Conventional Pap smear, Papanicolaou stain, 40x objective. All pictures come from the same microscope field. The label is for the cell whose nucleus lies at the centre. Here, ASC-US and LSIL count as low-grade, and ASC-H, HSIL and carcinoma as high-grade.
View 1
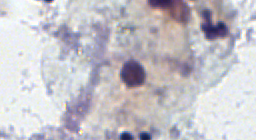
Classified as negative for intraepithelial lesion or malignancy (NILM).
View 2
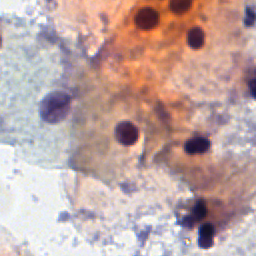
Read as negative for intraepithelial lesion or malignancy (NILM).
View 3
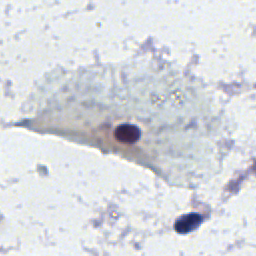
Interpretation: negative for intraepithelial lesion or malignancy (NILM).